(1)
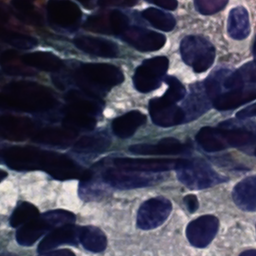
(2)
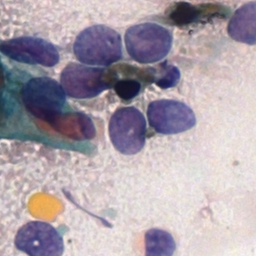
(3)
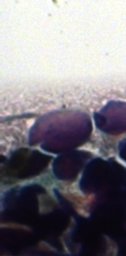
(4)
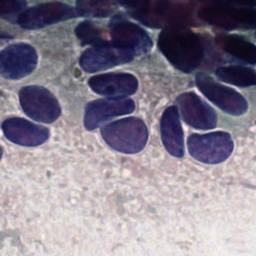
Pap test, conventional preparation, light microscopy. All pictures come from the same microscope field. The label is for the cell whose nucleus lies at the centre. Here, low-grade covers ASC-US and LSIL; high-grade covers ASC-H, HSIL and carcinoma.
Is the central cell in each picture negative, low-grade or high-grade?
Image 1: high-grade squamous abnormality (ASC-H, HSIL or carcinoma)
Image 2: high-grade squamous abnormality (ASC-H, HSIL or carcinoma)
Image 3: high-grade squamous abnormality (ASC-H, HSIL or carcinoma)
Image 4: high-grade squamous abnormality (ASC-H, HSIL or carcinoma)